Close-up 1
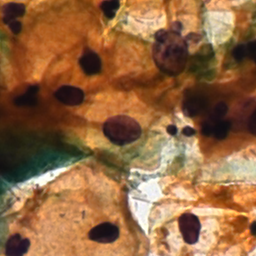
Conventional Pap smear, Papanicolaou stain, 40x objective.
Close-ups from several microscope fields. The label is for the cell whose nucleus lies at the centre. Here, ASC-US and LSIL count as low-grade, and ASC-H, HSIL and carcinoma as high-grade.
Interpretation: NILM.
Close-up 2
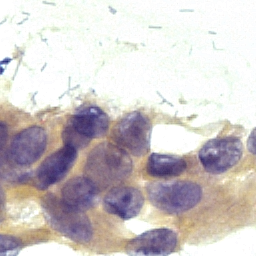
NILM.
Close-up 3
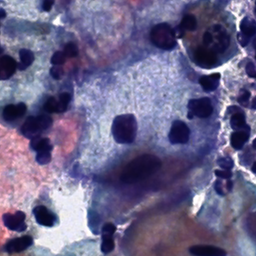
Classified as NILM.
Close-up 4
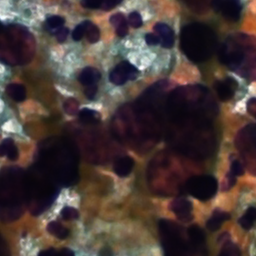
Seen here: high-grade (ASC-H or worse).
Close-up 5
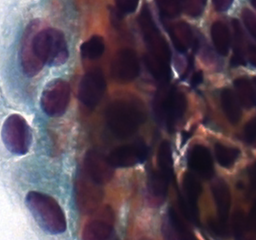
Interpretation: high-grade (ASC-H or worse).
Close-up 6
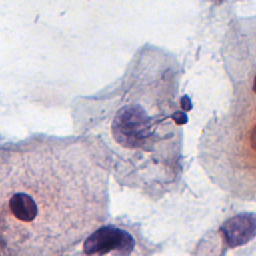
Classified as NILM.
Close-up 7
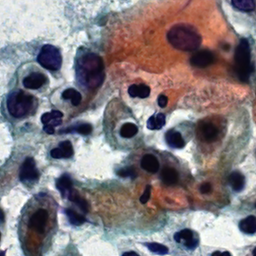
Seen here: atypical or low-grade squamous change (ASC-US or LSIL).
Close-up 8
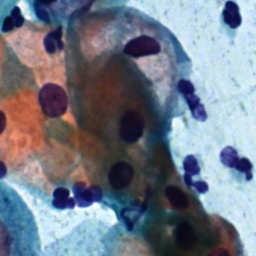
Seen here: NILM.